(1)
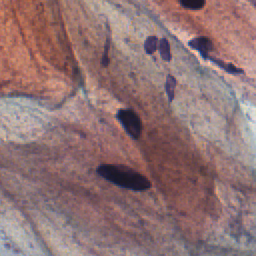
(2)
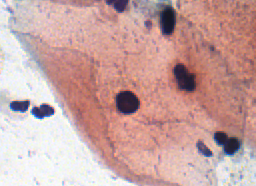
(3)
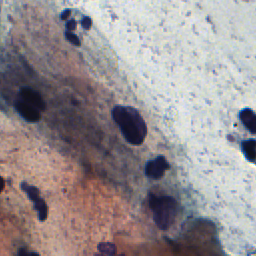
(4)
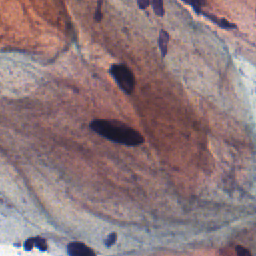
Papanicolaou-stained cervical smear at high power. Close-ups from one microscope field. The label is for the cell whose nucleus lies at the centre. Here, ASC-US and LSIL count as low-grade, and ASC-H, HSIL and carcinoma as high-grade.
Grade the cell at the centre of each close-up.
Image 1: NILM
Image 2: NILM
Image 3: NILM
Image 4: NILM